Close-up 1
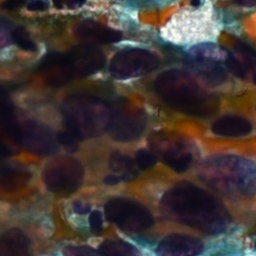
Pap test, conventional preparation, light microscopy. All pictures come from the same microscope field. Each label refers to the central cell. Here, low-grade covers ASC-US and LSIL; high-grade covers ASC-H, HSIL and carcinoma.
Grade: high-grade range, ASC-H to squamous cell carcinoma
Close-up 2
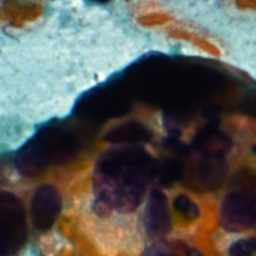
Grade: high-grade range, ASC-H to squamous cell carcinoma
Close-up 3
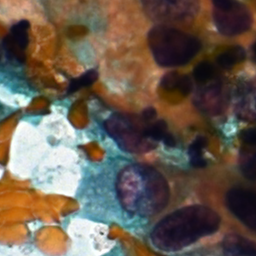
Grade: high-grade range, ASC-H to squamous cell carcinoma
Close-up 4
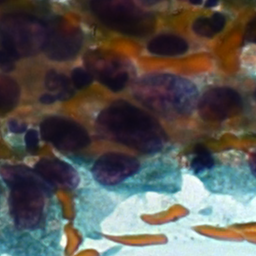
Grade: high-grade range, ASC-H to squamous cell carcinoma
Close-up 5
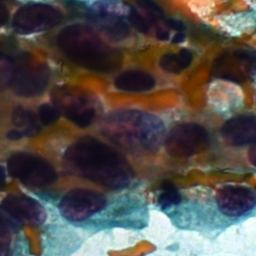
Grade: high-grade range, ASC-H to squamous cell carcinoma
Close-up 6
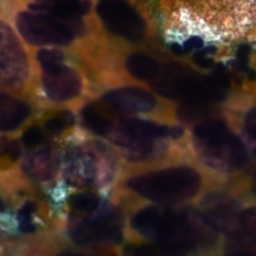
Grade: high-grade range, ASC-H to squamous cell carcinoma